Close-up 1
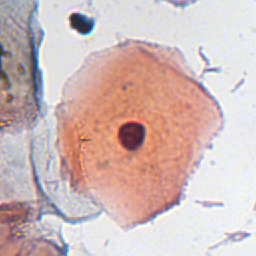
Papanicolaou-stained cervical smear at high power.
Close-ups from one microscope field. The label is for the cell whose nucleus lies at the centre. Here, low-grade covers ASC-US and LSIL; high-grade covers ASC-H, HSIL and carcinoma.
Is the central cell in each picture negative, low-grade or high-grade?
Interpretation: negative for intraepithelial lesion or malignancy (NILM).
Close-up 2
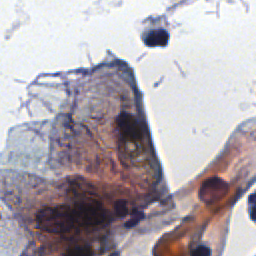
Seen here: negative for intraepithelial lesion or malignancy (NILM).
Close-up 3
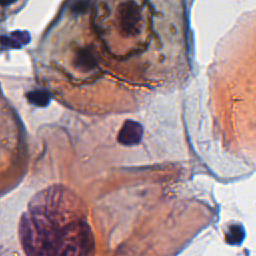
Negative for intraepithelial lesion or malignancy (NILM).